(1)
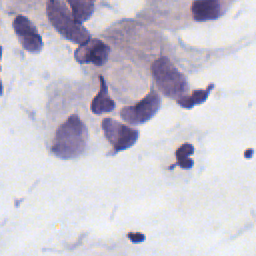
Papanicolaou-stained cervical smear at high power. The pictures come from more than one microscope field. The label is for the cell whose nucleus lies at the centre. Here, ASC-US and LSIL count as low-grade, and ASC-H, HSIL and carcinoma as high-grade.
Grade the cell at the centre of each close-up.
Interpretation: NILM.
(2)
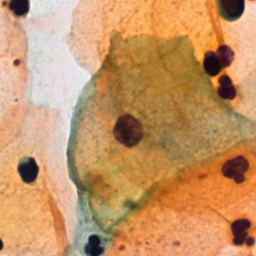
Seen here: NILM.
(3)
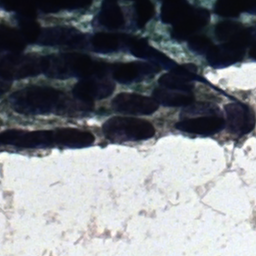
Read as high-grade.
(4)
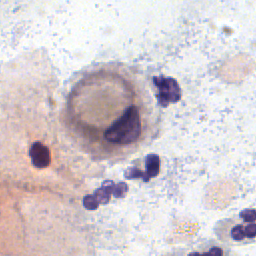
Classified as NILM.
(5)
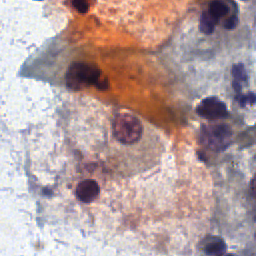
Read as NILM.
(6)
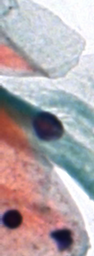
Read as NILM.